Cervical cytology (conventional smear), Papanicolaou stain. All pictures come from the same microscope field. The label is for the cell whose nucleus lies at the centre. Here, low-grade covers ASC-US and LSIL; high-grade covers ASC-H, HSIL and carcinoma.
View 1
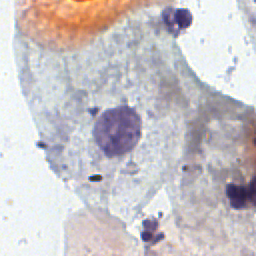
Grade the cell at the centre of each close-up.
Negative (NILM).
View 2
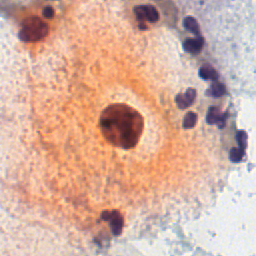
Classified as atypical or low-grade squamous change (ASC-US or LSIL).
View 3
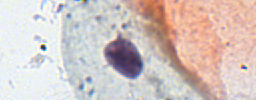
Seen here: negative (NILM).
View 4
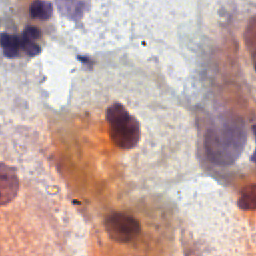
Classified as negative (NILM).